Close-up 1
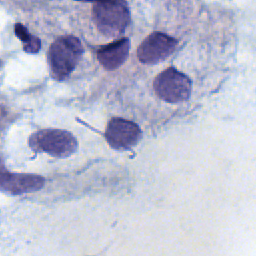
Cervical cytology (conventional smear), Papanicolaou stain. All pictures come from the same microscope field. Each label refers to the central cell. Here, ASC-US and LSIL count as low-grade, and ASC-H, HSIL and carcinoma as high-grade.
Grade: negative (NILM)
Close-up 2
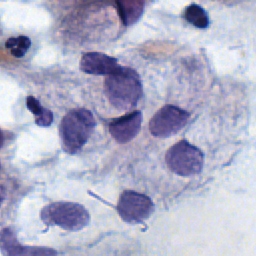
Grade: negative (NILM)
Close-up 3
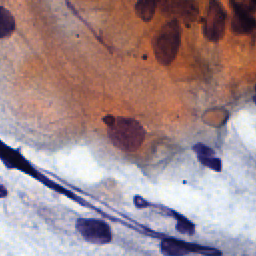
Grade: negative (NILM)
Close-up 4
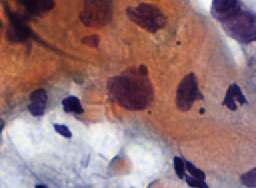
Grade: negative (NILM)
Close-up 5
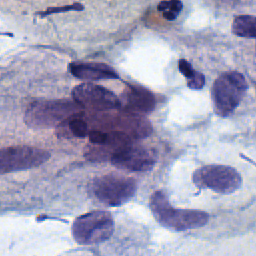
Grade: negative (NILM)